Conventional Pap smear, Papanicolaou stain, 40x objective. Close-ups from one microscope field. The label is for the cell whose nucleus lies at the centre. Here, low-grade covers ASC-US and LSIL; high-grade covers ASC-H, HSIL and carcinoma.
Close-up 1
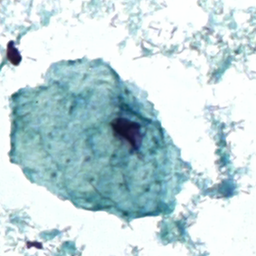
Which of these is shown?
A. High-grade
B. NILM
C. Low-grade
B. NILM
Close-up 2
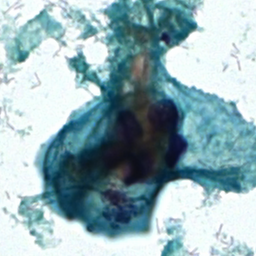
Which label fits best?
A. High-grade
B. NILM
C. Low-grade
B. NILM